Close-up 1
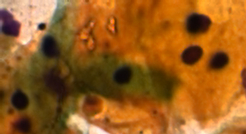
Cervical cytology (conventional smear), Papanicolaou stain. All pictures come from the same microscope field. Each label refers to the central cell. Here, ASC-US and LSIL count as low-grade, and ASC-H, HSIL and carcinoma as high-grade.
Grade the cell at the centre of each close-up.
Seen here: negative (NILM).
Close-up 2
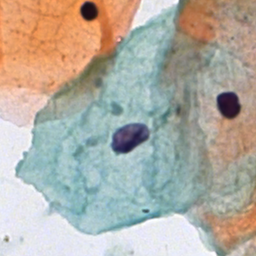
Interpretation: negative (NILM).